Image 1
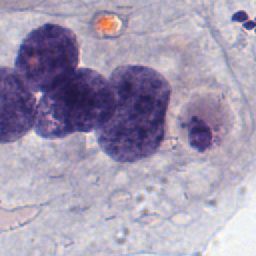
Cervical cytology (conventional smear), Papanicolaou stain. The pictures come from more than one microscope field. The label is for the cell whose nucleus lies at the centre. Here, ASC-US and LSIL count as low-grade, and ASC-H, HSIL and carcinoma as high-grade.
Interpretation: low-grade.
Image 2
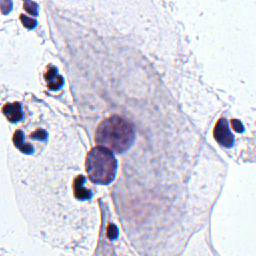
NILM.
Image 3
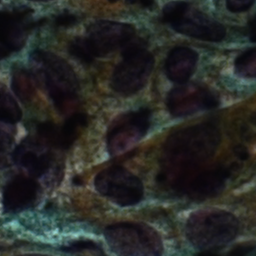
Read as high-grade squamous abnormality (ASC-H, HSIL or carcinoma).
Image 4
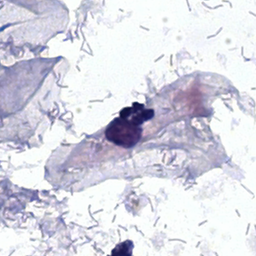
NILM.
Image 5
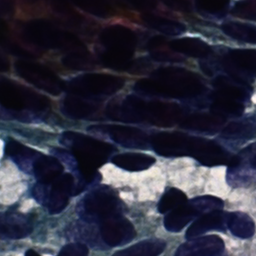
High-grade squamous abnormality (ASC-H, HSIL or carcinoma).